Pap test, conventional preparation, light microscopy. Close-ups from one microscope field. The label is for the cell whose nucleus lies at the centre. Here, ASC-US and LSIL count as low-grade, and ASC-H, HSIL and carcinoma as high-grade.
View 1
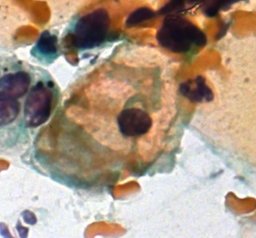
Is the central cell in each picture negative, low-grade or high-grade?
Negative (NILM).
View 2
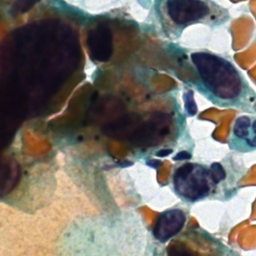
Read as high-grade (ASC-H or worse).
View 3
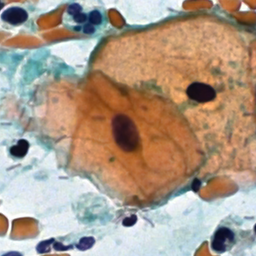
Interpretation: negative (NILM).